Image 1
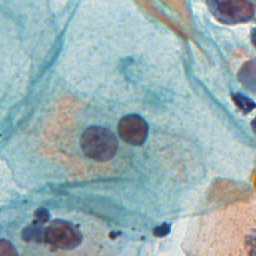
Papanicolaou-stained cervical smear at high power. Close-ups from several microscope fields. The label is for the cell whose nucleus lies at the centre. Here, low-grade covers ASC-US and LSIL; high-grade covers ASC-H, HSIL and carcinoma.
Negative (NILM).
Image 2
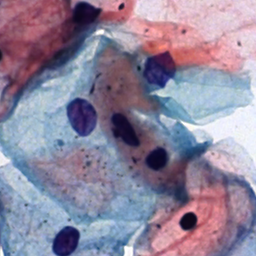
Seen here: negative (NILM).
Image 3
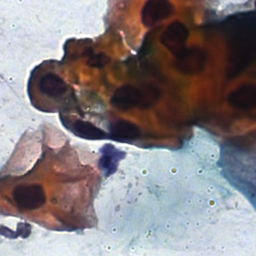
Low-grade.
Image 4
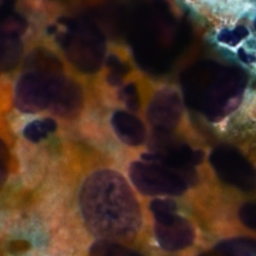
Read as high-grade.
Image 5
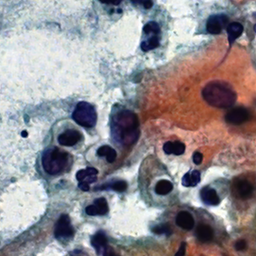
High-grade.
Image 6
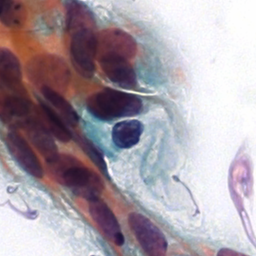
Interpretation: high-grade.
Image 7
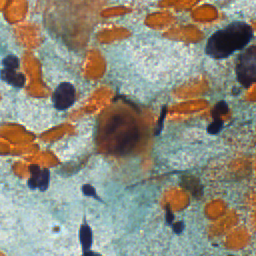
Seen here: negative (NILM).
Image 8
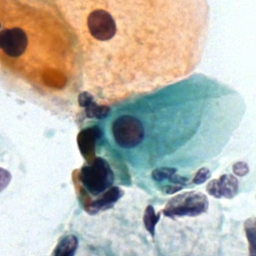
Classified as negative (NILM).